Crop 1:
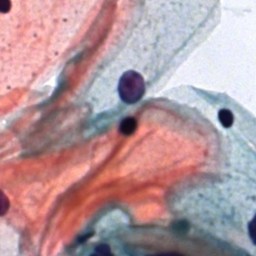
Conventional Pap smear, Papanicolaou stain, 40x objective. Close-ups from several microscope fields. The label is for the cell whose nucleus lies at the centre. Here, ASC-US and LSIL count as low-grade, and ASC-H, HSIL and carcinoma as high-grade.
{"grade": "NILM"}
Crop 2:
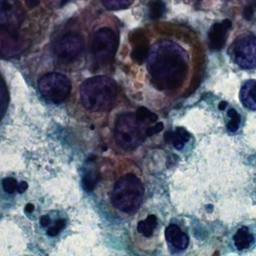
{"grade": "high-grade"}
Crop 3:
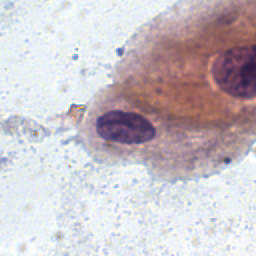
{"grade": "low-grade"}
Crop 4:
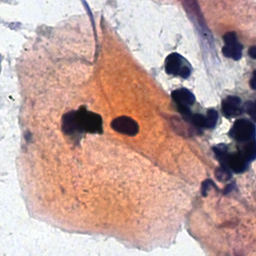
{"grade": "NILM"}